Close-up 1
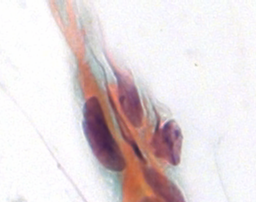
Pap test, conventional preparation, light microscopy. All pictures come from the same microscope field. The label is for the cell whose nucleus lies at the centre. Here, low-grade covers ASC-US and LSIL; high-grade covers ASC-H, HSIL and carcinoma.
Grade: high-grade
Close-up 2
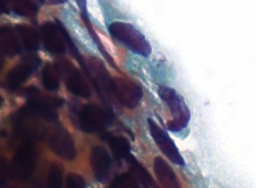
Grade: high-grade
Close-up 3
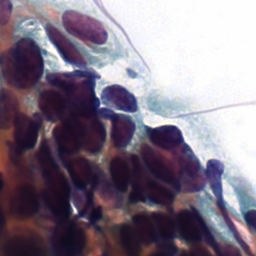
Grade: high-grade
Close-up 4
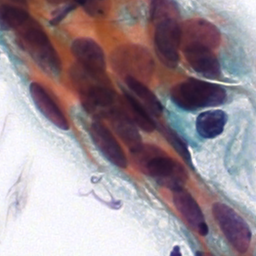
Grade: high-grade
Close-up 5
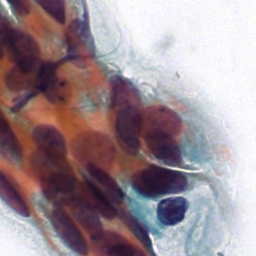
Grade: high-grade